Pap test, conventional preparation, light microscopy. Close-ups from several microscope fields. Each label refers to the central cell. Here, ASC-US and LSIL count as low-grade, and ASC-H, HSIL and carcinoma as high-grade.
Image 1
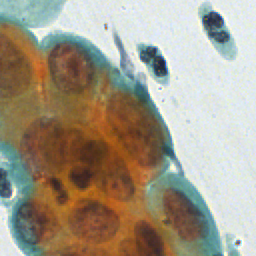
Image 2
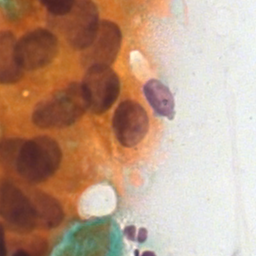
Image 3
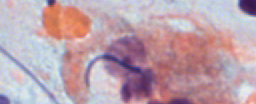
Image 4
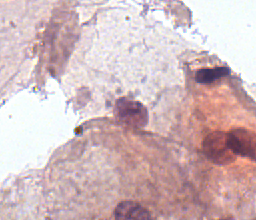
Image 1: high-grade
Image 2: high-grade
Image 3: NILM
Image 4: NILM